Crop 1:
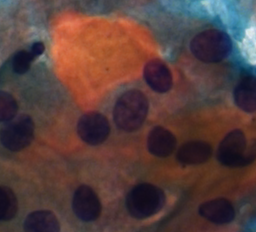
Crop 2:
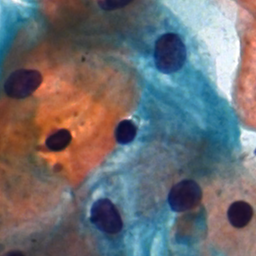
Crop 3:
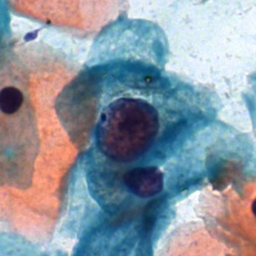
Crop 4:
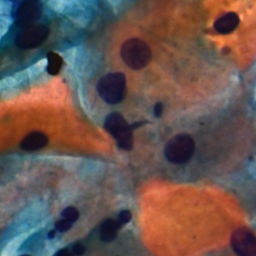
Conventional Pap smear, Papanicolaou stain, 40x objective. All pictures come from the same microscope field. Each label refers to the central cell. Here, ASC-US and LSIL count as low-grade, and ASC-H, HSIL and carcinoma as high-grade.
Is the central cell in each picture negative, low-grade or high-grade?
Crop 1: NILM
Crop 2: NILM
Crop 3: low-grade
Crop 4: NILM